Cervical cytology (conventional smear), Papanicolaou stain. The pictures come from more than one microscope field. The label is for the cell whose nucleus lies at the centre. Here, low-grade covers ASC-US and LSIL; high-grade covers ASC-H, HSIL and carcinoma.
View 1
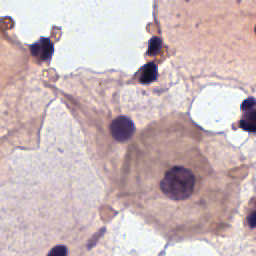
Seen here: negative (NILM).
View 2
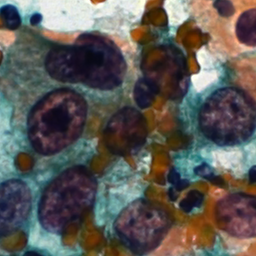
Read as high-grade range, ASC-H to squamous cell carcinoma.
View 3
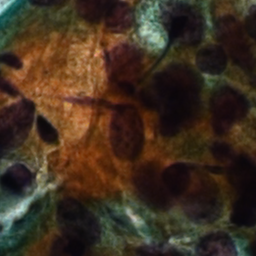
Classified as high-grade range, ASC-H to squamous cell carcinoma.
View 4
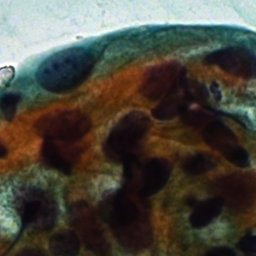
High-grade range, ASC-H to squamous cell carcinoma.